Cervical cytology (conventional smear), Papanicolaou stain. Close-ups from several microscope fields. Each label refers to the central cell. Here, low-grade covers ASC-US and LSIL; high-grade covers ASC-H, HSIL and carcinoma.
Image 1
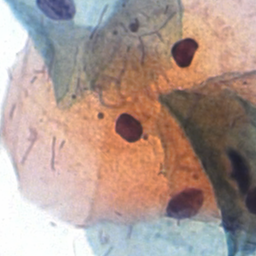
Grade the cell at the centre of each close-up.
Interpretation: NILM.
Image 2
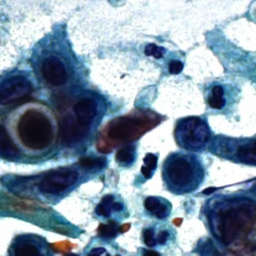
High-grade (ASC-H or worse).
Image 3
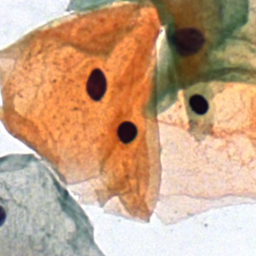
NILM.
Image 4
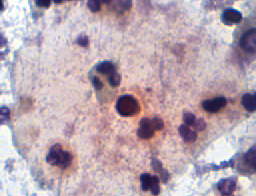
Classified as NILM.